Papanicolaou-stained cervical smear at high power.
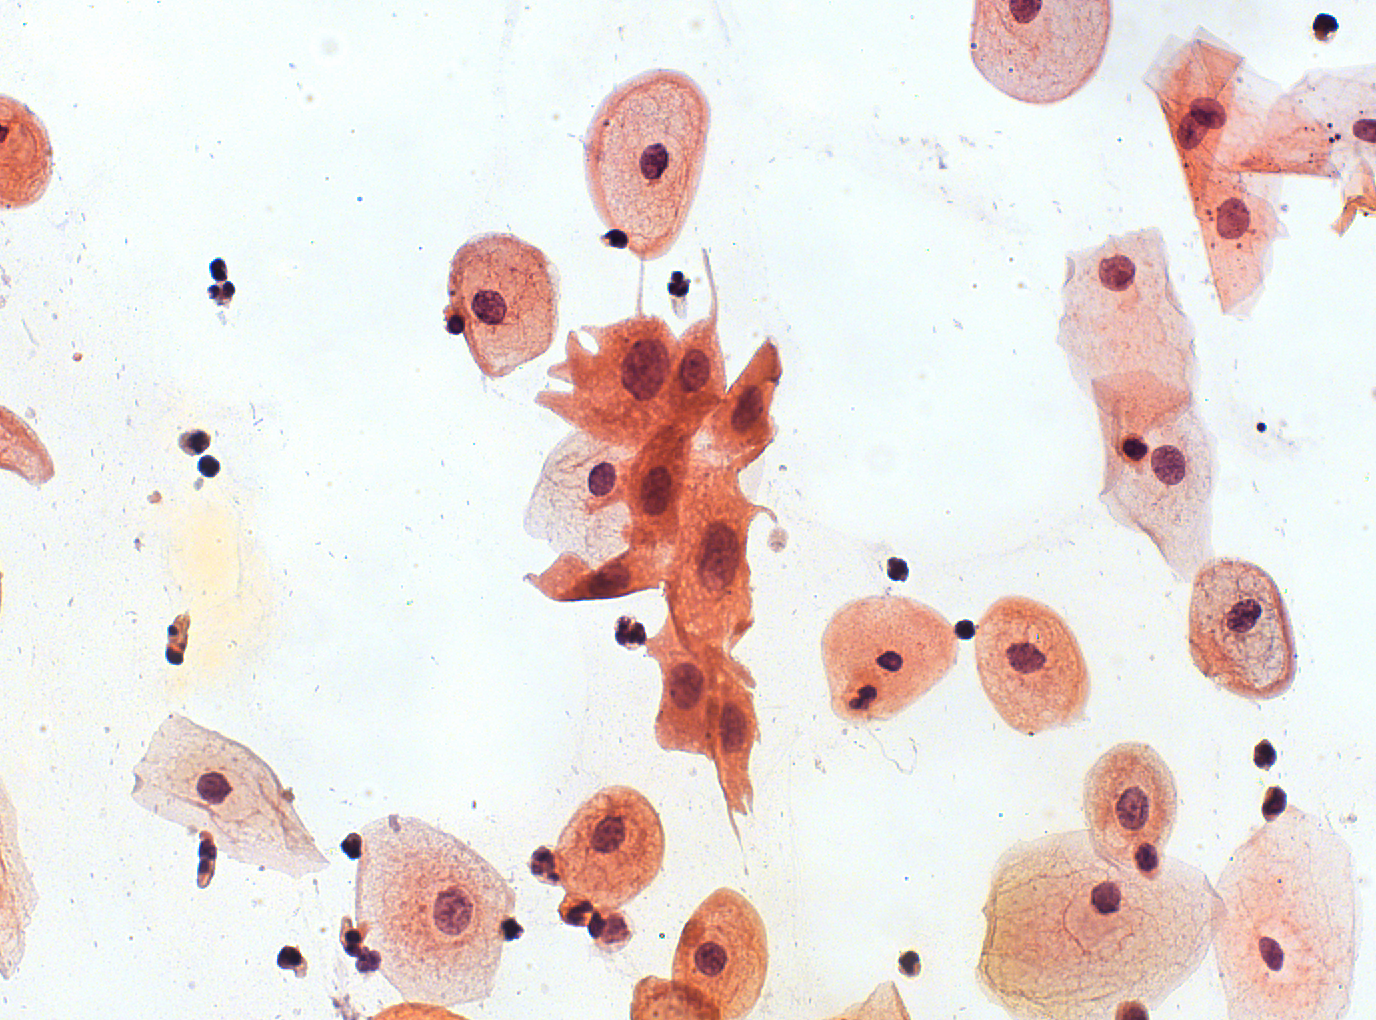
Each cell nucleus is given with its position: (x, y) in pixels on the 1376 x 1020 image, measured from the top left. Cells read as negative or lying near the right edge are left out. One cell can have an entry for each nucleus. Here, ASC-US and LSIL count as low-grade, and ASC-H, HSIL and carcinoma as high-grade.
1. Low-grade: (650, 365)
2. Low-grade: (697, 365)
3. Low-grade: (752, 407)
4. Low-grade: (663, 485)
5. Low-grade: (729, 566)
6. Low-grade: (599, 575)
7. Low-grade: (689, 682)
8. Low-grade: (733, 735)
Highest grade among these cells: atypical or low-grade squamous change (ASC-US or LSIL).